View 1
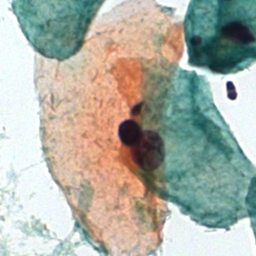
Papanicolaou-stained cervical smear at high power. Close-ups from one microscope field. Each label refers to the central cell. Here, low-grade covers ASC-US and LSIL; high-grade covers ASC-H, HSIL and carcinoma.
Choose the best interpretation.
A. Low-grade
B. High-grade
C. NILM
C. NILM
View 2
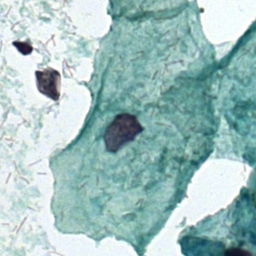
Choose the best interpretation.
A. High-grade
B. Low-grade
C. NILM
C. NILM